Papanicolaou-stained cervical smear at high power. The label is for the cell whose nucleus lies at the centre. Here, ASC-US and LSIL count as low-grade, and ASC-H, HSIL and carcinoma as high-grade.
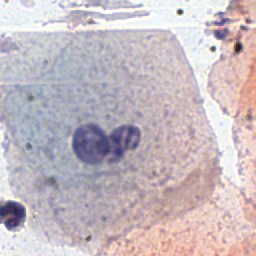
Seen here: negative (NILM).